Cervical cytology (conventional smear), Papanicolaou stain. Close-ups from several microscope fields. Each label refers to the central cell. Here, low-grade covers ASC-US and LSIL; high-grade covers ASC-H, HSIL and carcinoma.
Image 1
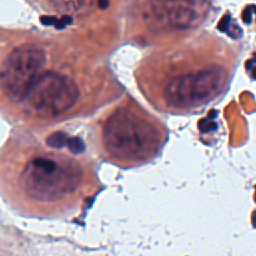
High-grade range, ASC-H to squamous cell carcinoma.
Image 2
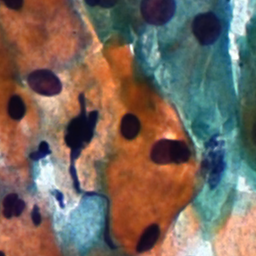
Interpretation: negative (NILM).
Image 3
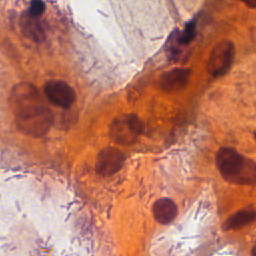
Read as negative (NILM).
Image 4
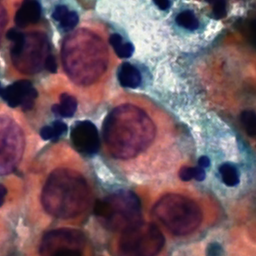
Read as high-grade range, ASC-H to squamous cell carcinoma.
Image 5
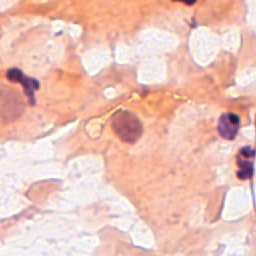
Seen here: negative (NILM).
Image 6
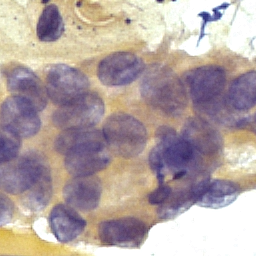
Classified as negative (NILM).
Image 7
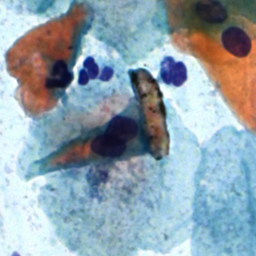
Interpretation: negative (NILM).
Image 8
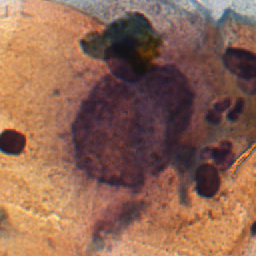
Classified as low-grade range, ASC-US to LSIL.